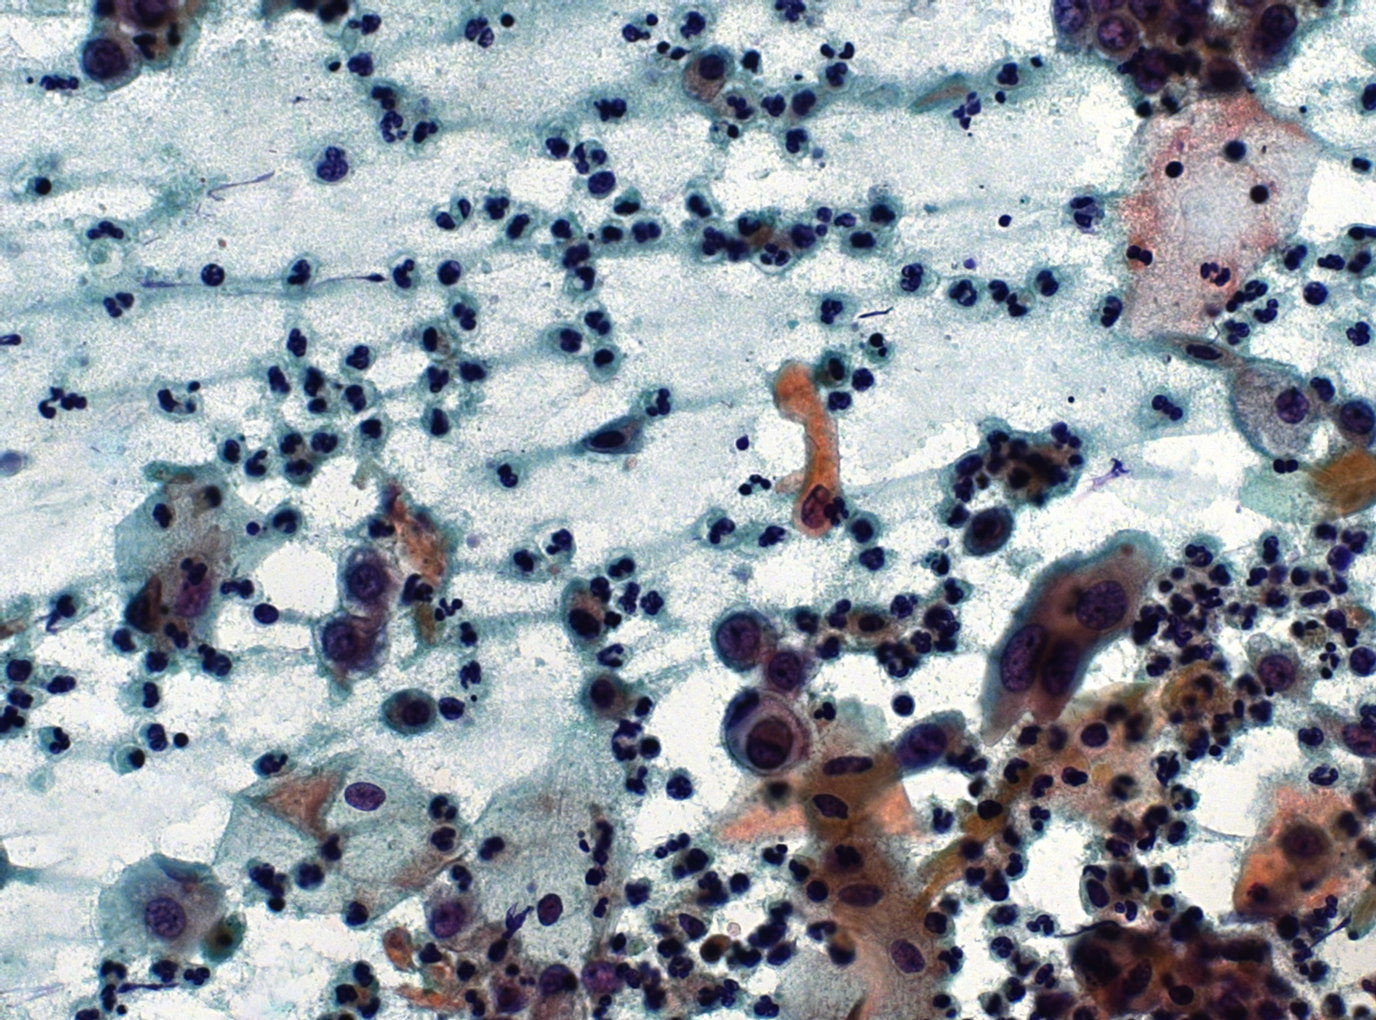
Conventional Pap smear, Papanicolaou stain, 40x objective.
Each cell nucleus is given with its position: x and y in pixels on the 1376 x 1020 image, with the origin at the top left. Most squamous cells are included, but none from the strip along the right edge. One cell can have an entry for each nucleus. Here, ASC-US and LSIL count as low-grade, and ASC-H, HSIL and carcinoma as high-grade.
1. High-grade: x=1070, y=6
2. High-grade: x=1120, y=28
3. High-grade: x=100, y=55
4. High-grade: x=1153, y=71
5. NILM: x=1172, y=168
6. NILM: x=1256, y=194
7. Low-grade: x=816, y=509
8. High-grade: x=368, y=577
9. Low-grade: x=200, y=592
10. High-grade: x=1104, y=606
11. High-grade: x=744, y=625
12. High-grade: x=340, y=639
13. High-grade: x=1024, y=655
14. High-grade: x=789, y=665
15. High-grade: x=1064, y=666
16. High-grade: x=738, y=701
17. Low-grade: x=1094, y=733
18. High-grade: x=773, y=742
19. High-grade: x=922, y=744
20. Low-grade: x=844, y=758
21. Low-grade: x=364, y=792
22. Low-grade: x=830, y=800
23. Low-grade: x=867, y=890
24. NILM: x=552, y=908
25. Low-grade: x=448, y=914
26. Low-grade: x=167, y=915
27. Low-grade: x=906, y=954
28. High-grade: x=1094, y=964
29. High-grade: x=1140, y=977
Most severe finding listed: high-grade range, ASC-H to squamous cell carcinoma.